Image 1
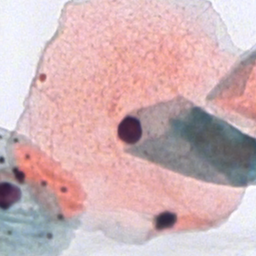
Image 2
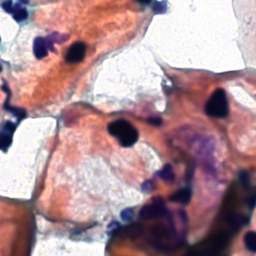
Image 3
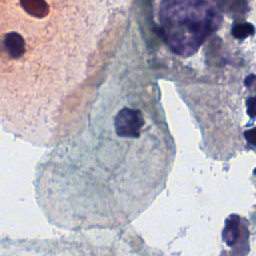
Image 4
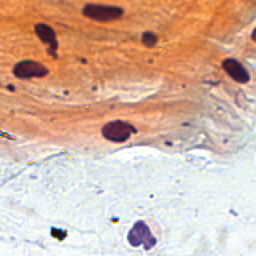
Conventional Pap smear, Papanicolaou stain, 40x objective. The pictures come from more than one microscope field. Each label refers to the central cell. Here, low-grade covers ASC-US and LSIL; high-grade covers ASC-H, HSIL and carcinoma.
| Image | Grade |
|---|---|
| 1 | negative for intraepithelial lesion or malignancy (NILM) |
| 2 | low-grade range, ASC-US to LSIL |
| 3 | negative for intraepithelial lesion or malignancy (NILM) |
| 4 | negative for intraepithelial lesion or malignancy (NILM) |